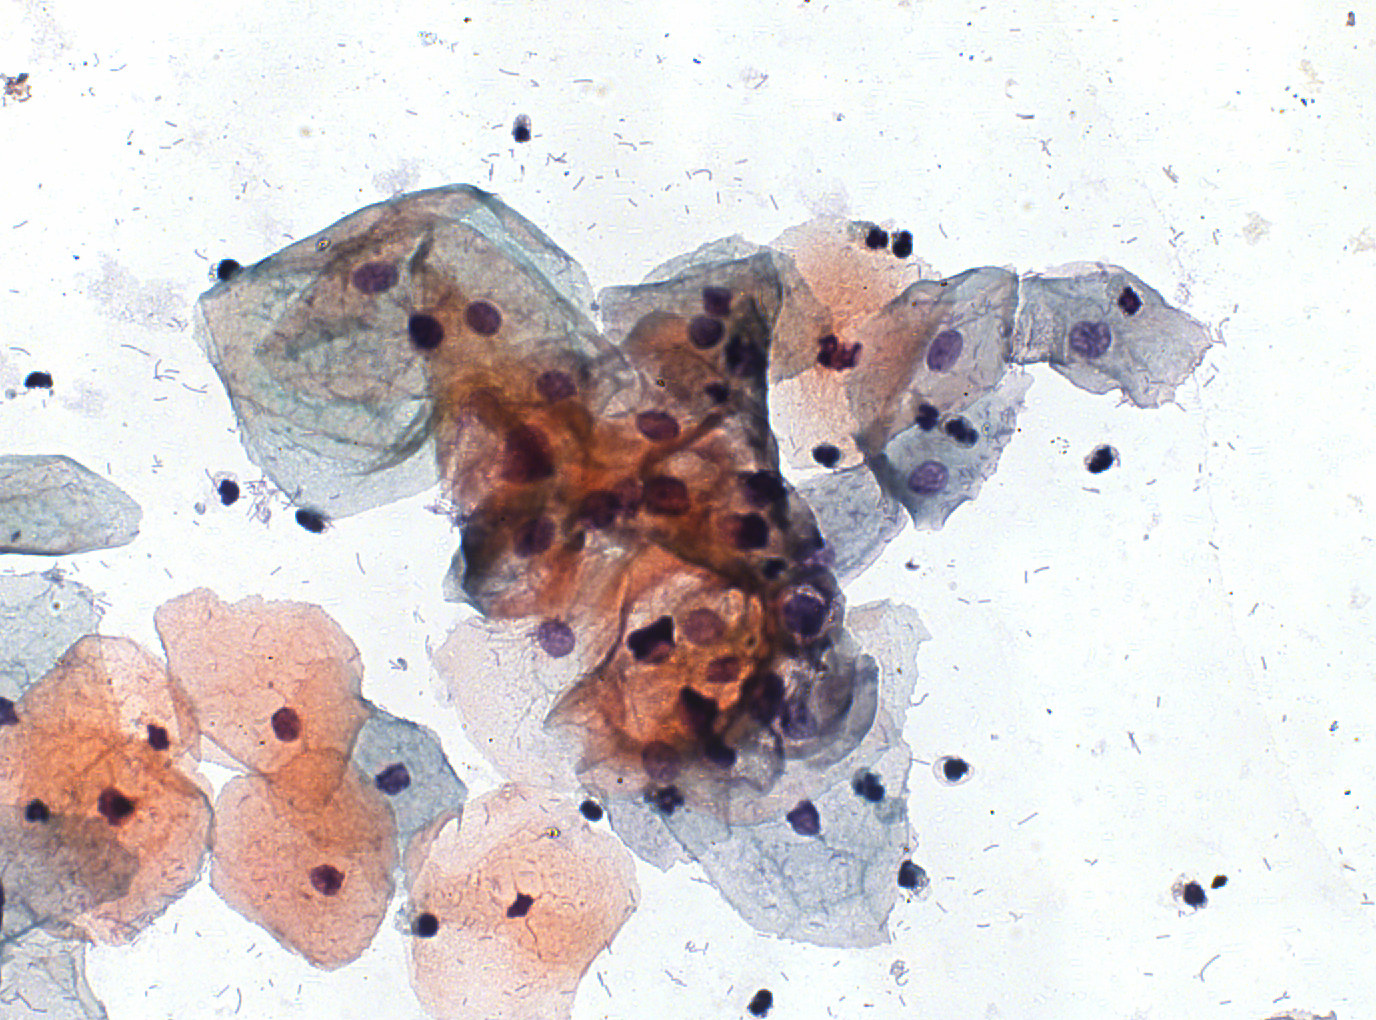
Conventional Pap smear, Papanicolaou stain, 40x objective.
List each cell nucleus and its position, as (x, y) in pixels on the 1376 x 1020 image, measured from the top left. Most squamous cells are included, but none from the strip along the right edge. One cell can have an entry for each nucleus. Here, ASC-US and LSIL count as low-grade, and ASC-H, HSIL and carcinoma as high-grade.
Atypical or low-grade squamous change (ASC-US or LSIL): (719, 292); (708, 330); (840, 353); (739, 356); (664, 425); (530, 465); (668, 491); (602, 507); (528, 526); (743, 531); (808, 614); (715, 622); (657, 636); (728, 661); (767, 696); (695, 707); (802, 718); (727, 757); (659, 760)
NILM: (377, 272); (488, 312); (435, 329); (1089, 339); (943, 345); (564, 379); (922, 472); (560, 635); (287, 721); (388, 777); (118, 799); (799, 812); (319, 876); (517, 905)
Most severe finding listed: atypical or low-grade squamous change (ASC-US or LSIL).